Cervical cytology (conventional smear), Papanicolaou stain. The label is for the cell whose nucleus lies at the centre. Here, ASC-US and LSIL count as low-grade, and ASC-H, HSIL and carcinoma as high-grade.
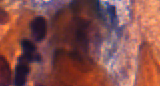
Negative for intraepithelial lesion or malignancy (NILM).